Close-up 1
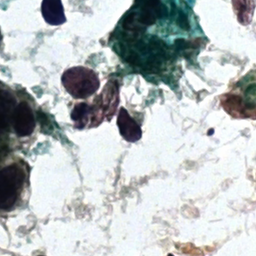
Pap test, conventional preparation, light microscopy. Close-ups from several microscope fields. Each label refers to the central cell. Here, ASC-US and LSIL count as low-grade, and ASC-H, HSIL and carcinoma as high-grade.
Interpretation: high-grade range, ASC-H to squamous cell carcinoma.
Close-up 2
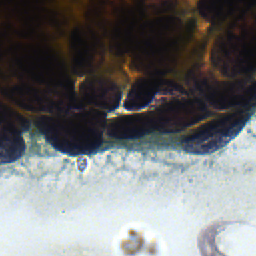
Seen here: high-grade range, ASC-H to squamous cell carcinoma.
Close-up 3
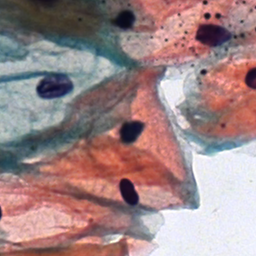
Classified as negative for intraepithelial lesion or malignancy (NILM).
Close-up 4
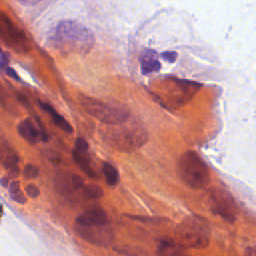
Classified as low-grade.
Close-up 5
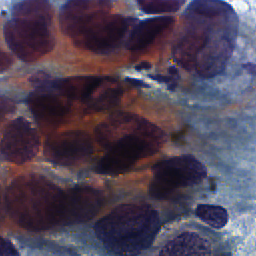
Read as high-grade range, ASC-H to squamous cell carcinoma.
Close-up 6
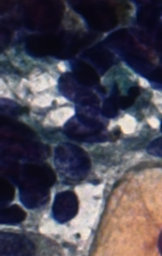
High-grade range, ASC-H to squamous cell carcinoma.
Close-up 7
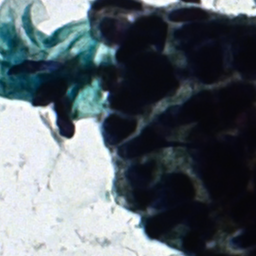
High-grade range, ASC-H to squamous cell carcinoma.
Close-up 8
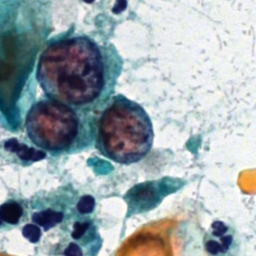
Classified as high-grade range, ASC-H to squamous cell carcinoma.